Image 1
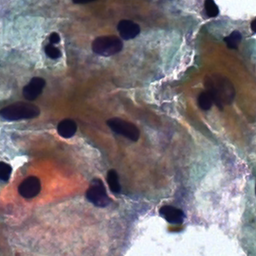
Pap test, conventional preparation, light microscopy.
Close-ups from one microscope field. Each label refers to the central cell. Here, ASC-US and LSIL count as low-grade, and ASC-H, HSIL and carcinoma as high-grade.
Interpretation: NILM.
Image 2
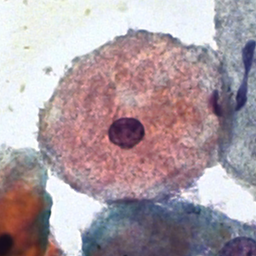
Classified as NILM.
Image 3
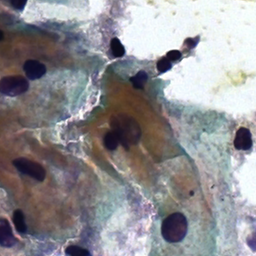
Read as NILM.